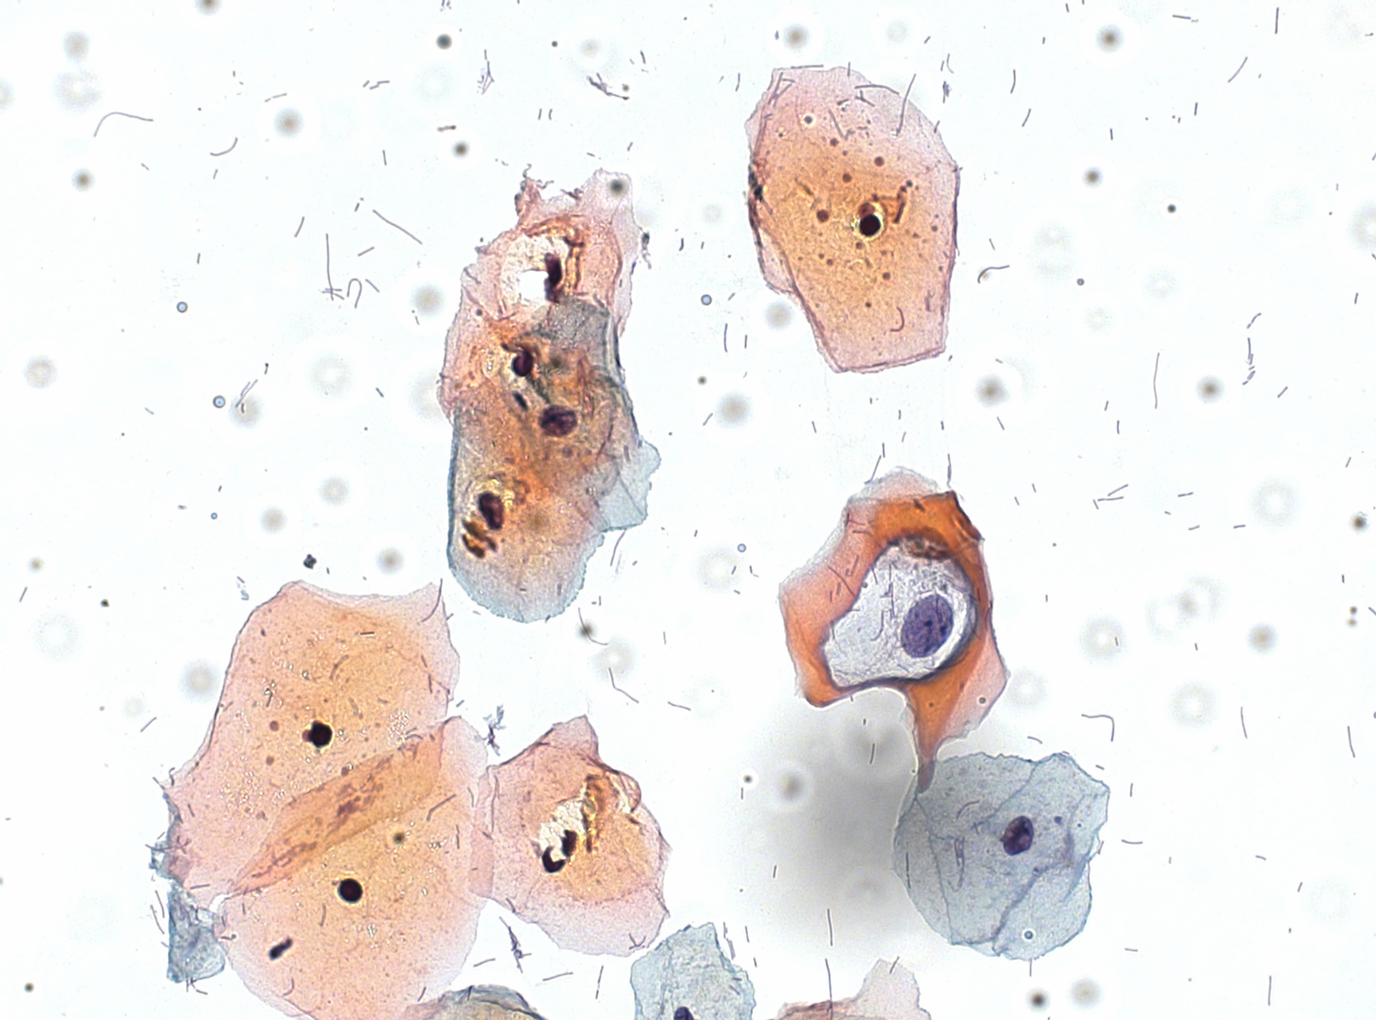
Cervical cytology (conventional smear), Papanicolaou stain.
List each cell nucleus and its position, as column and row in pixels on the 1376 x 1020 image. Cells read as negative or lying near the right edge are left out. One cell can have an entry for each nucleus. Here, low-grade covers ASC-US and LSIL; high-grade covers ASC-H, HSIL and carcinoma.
- column 930, row 628: atypical or low-grade squamous change (ASC-US or LSIL)
Highest grade among these cells: low-grade (ASC-US or LSIL).